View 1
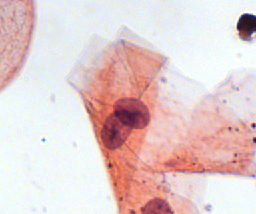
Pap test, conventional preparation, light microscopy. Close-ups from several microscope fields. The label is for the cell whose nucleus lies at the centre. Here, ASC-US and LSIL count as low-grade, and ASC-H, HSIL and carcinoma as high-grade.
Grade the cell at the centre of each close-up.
Classified as NILM.
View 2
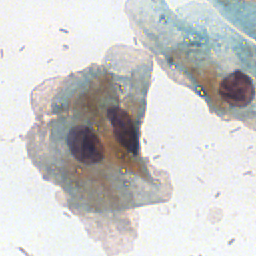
Seen here: NILM.
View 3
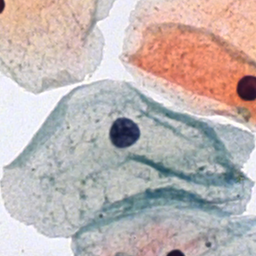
Read as NILM.
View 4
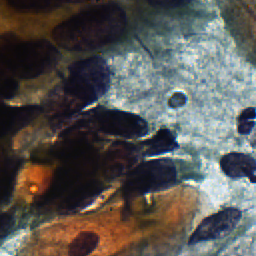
Seen here: high-grade squamous abnormality (ASC-H, HSIL or carcinoma).